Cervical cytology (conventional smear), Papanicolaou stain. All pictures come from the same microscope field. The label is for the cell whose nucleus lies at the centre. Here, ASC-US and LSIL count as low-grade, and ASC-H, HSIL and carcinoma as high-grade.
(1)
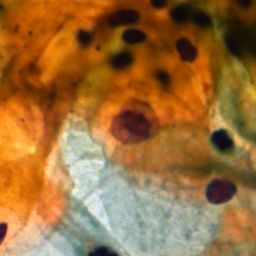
Grade: negative (NILM)
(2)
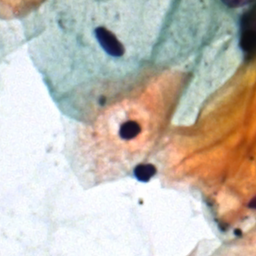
Grade: negative (NILM)